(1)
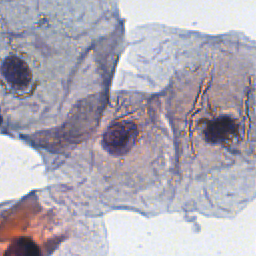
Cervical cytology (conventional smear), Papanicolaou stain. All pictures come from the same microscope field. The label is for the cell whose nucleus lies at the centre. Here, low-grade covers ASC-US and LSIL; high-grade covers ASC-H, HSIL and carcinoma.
Seen here: NILM.
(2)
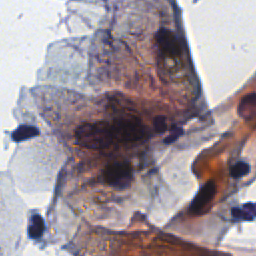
Read as NILM.
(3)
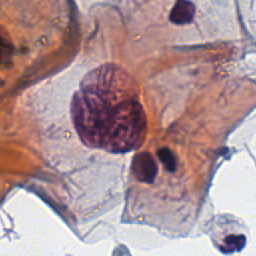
Interpretation: low-grade range, ASC-US to LSIL.